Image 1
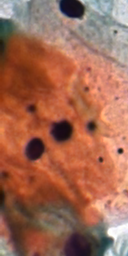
Papanicolaou-stained cervical smear at high power.
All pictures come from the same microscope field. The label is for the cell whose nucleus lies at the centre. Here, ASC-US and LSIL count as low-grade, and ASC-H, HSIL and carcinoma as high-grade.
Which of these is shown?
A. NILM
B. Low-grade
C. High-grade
A. NILM
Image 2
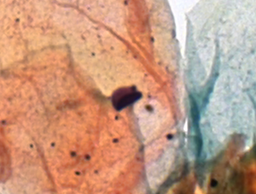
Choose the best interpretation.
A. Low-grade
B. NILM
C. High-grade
B. NILM